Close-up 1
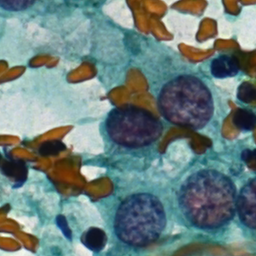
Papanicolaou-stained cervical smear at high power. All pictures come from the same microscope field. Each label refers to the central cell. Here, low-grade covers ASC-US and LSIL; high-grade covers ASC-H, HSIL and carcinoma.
Seen here: high-grade squamous abnormality (ASC-H, HSIL or carcinoma).
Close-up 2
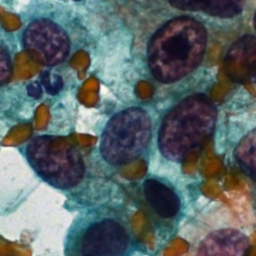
Classified as high-grade squamous abnormality (ASC-H, HSIL or carcinoma).
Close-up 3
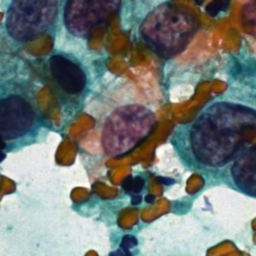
Seen here: high-grade squamous abnormality (ASC-H, HSIL or carcinoma).
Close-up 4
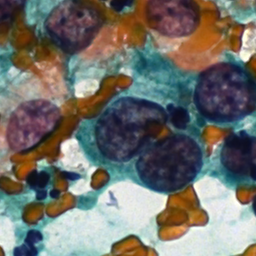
Read as high-grade squamous abnormality (ASC-H, HSIL or carcinoma).
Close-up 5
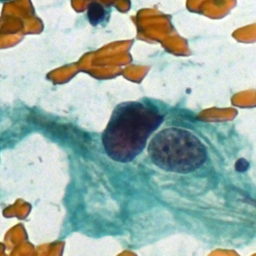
Seen here: low-grade.